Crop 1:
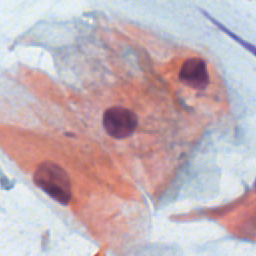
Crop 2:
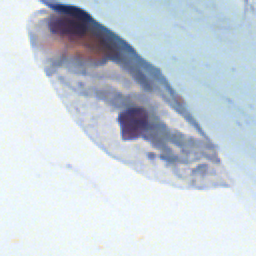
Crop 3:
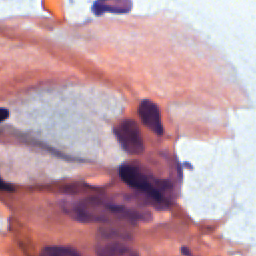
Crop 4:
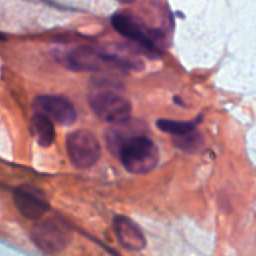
Papanicolaou-stained cervical smear at high power.
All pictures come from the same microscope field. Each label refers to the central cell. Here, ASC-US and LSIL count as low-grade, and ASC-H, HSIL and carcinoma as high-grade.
Crop 1: negative for intraepithelial lesion or malignancy (NILM)
Crop 2: negative for intraepithelial lesion or malignancy (NILM)
Crop 3: negative for intraepithelial lesion or malignancy (NILM)
Crop 4: negative for intraepithelial lesion or malignancy (NILM)